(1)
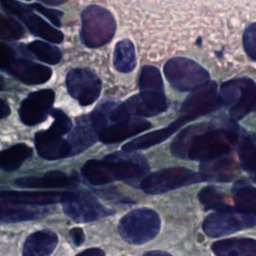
Pap test, conventional preparation, light microscopy.
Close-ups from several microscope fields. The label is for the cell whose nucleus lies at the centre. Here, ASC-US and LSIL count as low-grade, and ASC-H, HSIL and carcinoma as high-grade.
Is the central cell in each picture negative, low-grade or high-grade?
Interpretation: high-grade range, ASC-H to squamous cell carcinoma.
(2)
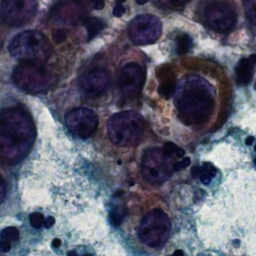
Classified as high-grade range, ASC-H to squamous cell carcinoma.
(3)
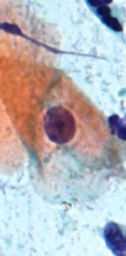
Seen here: NILM.
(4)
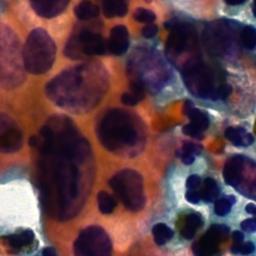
Seen here: high-grade range, ASC-H to squamous cell carcinoma.